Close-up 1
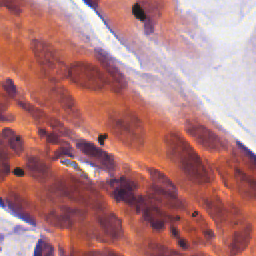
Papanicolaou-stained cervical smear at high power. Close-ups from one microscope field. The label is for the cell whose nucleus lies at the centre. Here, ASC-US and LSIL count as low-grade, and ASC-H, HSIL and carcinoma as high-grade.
{"grade": "low-grade"}
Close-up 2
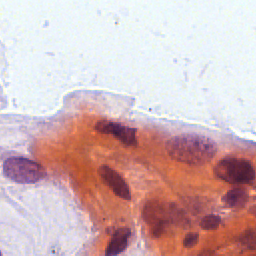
{"grade": "low-grade"}
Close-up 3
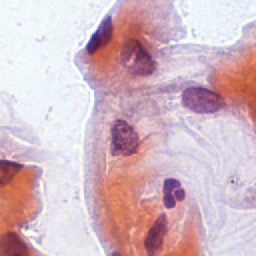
{"grade": "low-grade"}